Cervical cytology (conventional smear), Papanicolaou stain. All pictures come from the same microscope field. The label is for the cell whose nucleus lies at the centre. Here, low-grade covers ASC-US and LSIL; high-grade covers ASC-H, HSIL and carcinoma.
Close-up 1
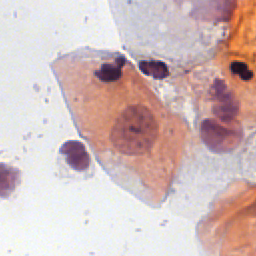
{"grade": "low-grade"}
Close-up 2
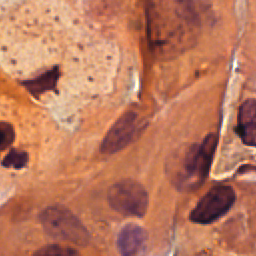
{"grade": "low-grade"}